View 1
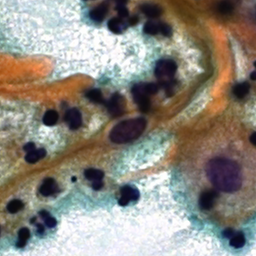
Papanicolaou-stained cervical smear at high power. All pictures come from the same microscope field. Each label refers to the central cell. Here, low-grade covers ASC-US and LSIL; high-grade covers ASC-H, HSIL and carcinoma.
Classified as high-grade squamous abnormality (ASC-H, HSIL or carcinoma).
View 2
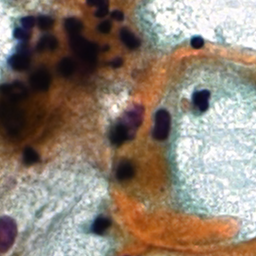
Seen here: high-grade squamous abnormality (ASC-H, HSIL or carcinoma).